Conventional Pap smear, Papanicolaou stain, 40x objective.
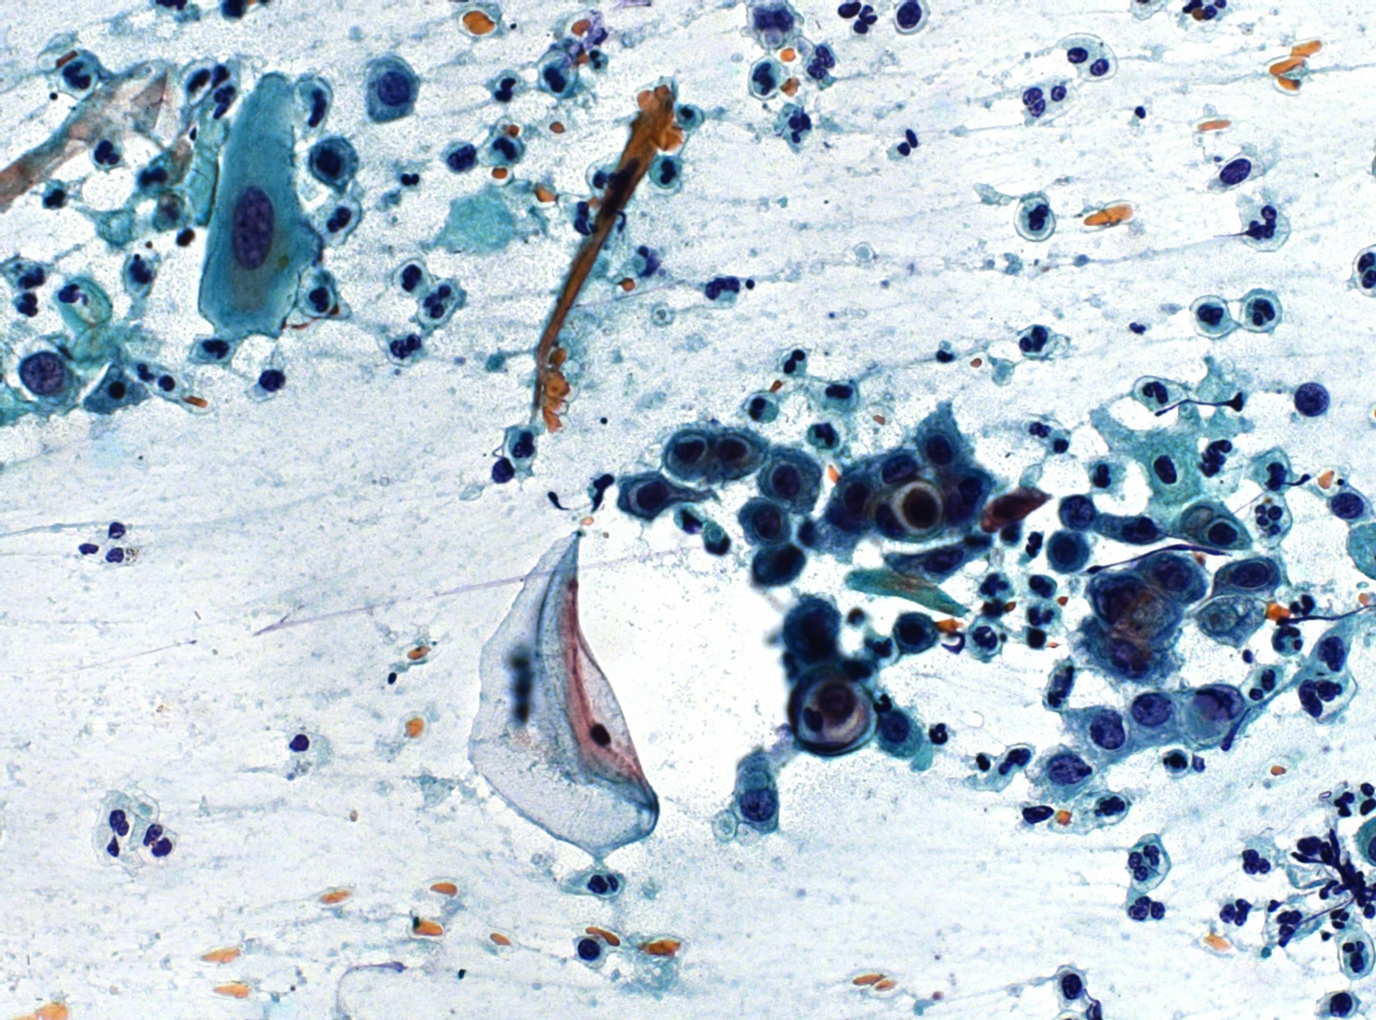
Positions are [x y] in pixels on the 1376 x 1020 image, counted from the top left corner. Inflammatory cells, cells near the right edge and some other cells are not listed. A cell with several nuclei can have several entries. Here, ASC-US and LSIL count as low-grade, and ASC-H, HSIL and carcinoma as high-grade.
High-grade range, ASC-H to squamous cell carcinoma: [387 86]; [621 189]; [39 376]; [939 443]; [689 446]; [733 446]; [899 465]; [791 478]; [970 483]; [851 489]; [654 493]; [954 503]; [1079 506]; [921 507]; [1013 507]; [1197 511]; [773 520]; [892 528]; [1219 532]; [1063 551]; [788 556]; [946 558]; [1169 570]; [1251 572]; [1131 607]; [1213 616]; [807 626]; [1224 700]; [832 702]; [1158 703]; [1108 730]; [1067 768]; [762 808]
Low-grade: [252 226]; [1167 470]
Listed nuclei by grade: 33 high-grade and 2 low-grade.
Highest grade among these cells: high-grade (ASC-H or worse).